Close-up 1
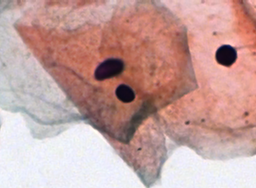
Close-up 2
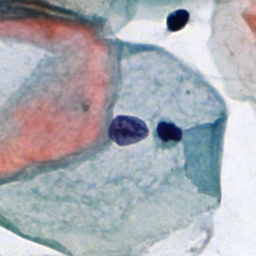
Conventional Pap smear, Papanicolaou stain, 40x objective.
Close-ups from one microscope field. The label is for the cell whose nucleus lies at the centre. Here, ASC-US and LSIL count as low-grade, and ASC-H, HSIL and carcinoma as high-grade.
Close-up 1: NILM
Close-up 2: NILM